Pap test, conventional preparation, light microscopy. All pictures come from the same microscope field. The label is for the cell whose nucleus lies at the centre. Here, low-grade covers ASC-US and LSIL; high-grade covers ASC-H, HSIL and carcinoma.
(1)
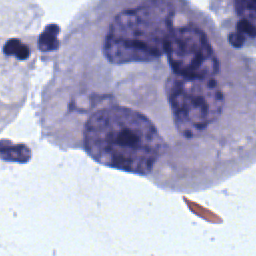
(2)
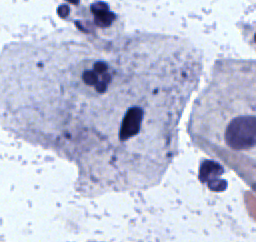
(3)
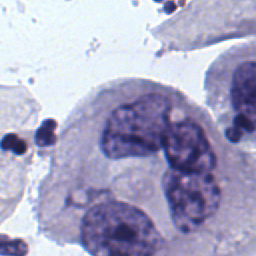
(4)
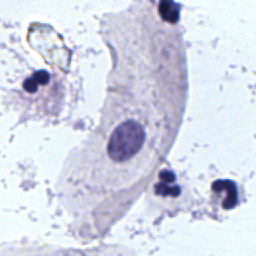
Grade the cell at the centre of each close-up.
Image 1: atypical or low-grade squamous change (ASC-US or LSIL)
Image 2: negative (NILM)
Image 3: atypical or low-grade squamous change (ASC-US or LSIL)
Image 4: negative (NILM)